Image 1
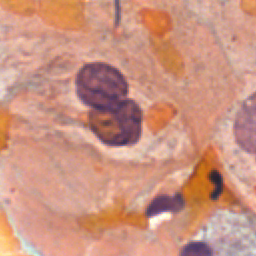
Conventional Pap smear, Papanicolaou stain, 40x objective.
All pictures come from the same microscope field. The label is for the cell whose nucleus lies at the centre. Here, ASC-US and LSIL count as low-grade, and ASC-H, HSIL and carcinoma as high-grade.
{"grade": "low-grade"}
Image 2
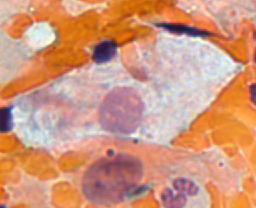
{"grade": "NILM"}
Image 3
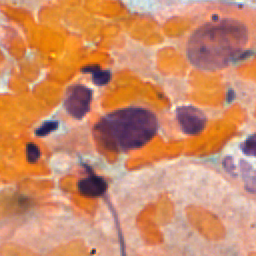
{"grade": "low-grade"}
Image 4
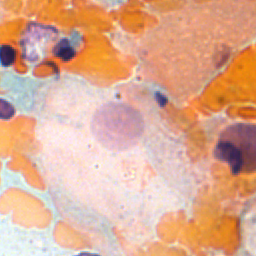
{"grade": "NILM"}